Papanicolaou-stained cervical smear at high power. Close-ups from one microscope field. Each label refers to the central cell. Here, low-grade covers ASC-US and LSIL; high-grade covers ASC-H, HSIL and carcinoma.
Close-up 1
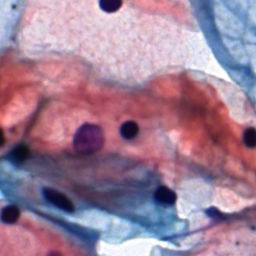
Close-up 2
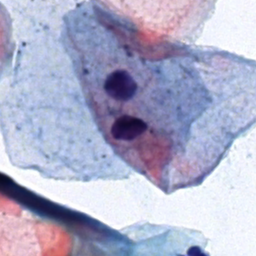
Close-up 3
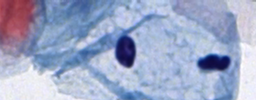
{"close-up_1": "NILM", "close-up_2": "NILM", "close-up_3": "NILM"}